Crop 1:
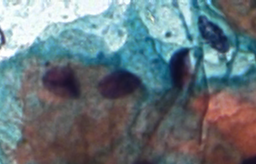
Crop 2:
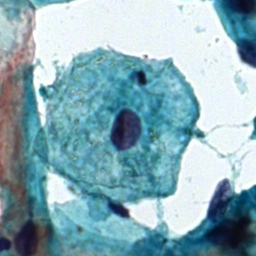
Cervical cytology (conventional smear), Papanicolaou stain.
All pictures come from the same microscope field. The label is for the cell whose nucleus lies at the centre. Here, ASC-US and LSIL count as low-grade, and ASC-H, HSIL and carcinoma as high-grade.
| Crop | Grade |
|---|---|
| 1 | negative (NILM) |
| 2 | negative (NILM) |